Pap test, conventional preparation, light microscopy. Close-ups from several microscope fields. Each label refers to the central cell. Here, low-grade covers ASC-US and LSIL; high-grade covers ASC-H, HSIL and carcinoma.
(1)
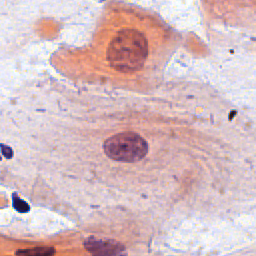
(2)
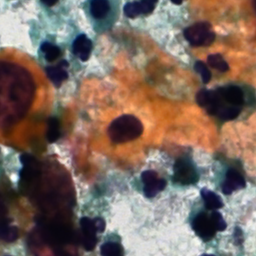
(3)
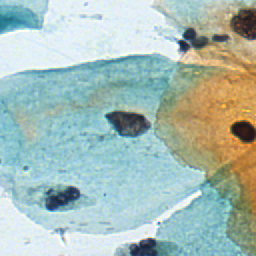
Image 1: NILM
Image 2: NILM
Image 3: NILM